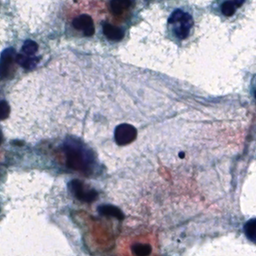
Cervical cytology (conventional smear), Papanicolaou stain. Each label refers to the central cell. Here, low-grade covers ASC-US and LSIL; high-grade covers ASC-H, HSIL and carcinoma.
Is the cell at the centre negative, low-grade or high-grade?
Interpretation: negative for intraepithelial lesion or malignancy (NILM).